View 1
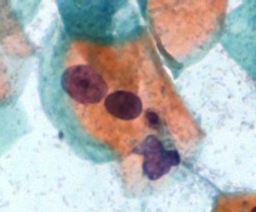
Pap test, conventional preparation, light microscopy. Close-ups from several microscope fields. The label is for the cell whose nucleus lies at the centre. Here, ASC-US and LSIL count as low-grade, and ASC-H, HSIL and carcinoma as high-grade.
NILM.
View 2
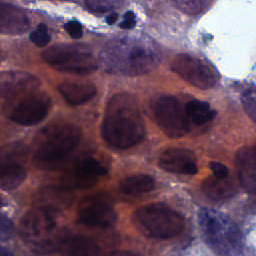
Read as high-grade squamous abnormality (ASC-H, HSIL or carcinoma).
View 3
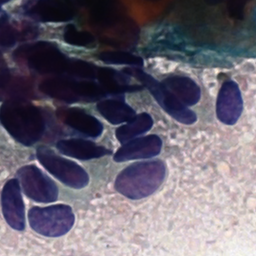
Read as high-grade squamous abnormality (ASC-H, HSIL or carcinoma).